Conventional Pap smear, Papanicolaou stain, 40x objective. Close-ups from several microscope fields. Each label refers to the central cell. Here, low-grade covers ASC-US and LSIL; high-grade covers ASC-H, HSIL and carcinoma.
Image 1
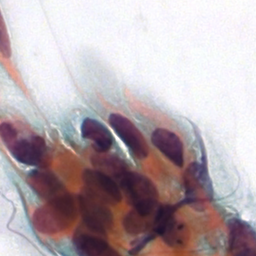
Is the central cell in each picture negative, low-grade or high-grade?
Interpretation: high-grade range, ASC-H to squamous cell carcinoma.
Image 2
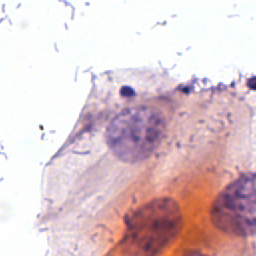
Seen here: low-grade (ASC-US or LSIL).
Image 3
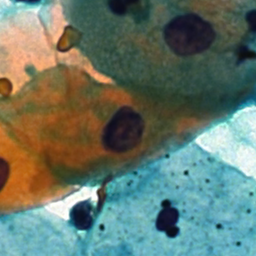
Read as low-grade (ASC-US or LSIL).
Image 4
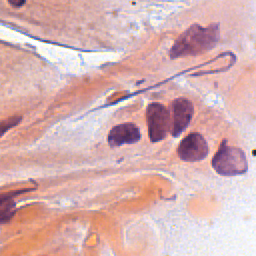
Interpretation: negative for intraepithelial lesion or malignancy (NILM).
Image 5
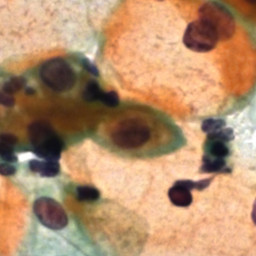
Interpretation: negative for intraepithelial lesion or malignancy (NILM).